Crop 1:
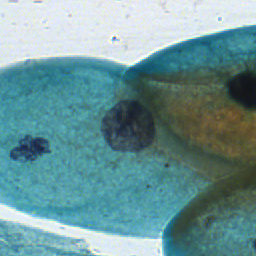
Pap test, conventional preparation, light microscopy.
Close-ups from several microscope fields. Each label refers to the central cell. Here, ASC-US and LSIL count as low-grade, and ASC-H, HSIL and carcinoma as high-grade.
Grade: low-grade
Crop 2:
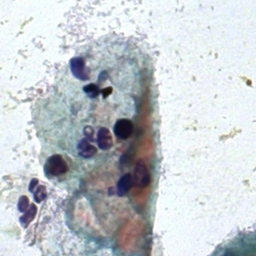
Grade: negative (NILM)